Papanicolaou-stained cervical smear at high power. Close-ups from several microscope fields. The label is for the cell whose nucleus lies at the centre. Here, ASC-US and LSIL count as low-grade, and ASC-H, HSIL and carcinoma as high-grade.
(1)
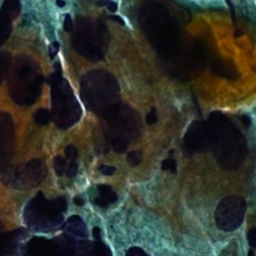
Grade: high-grade
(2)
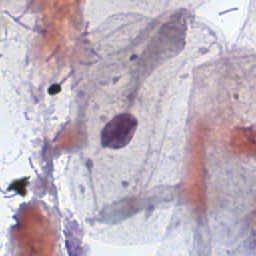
Grade: NILM
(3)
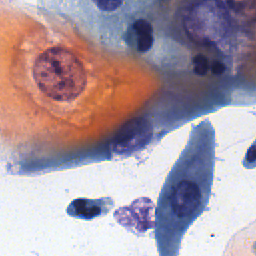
Grade: NILM
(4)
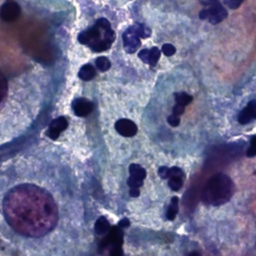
Grade: NILM
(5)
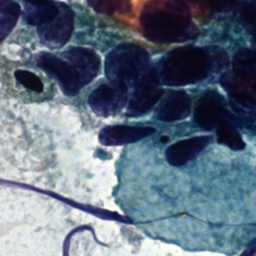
Grade: high-grade